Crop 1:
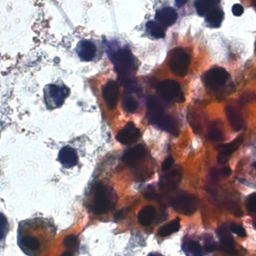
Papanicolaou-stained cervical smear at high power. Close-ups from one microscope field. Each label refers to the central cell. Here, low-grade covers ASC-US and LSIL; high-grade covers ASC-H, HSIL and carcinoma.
Interpretation: high-grade (ASC-H or worse).
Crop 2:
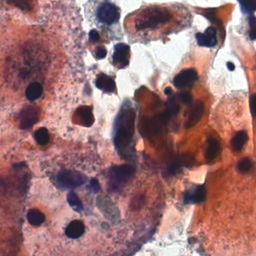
Classified as high-grade (ASC-H or worse).
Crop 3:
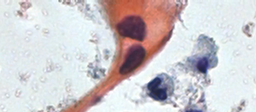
Interpretation: low-grade.
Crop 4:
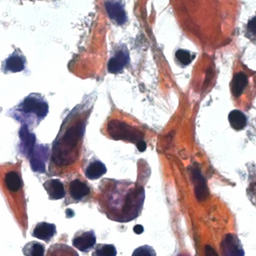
High-grade (ASC-H or worse).